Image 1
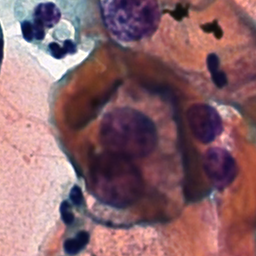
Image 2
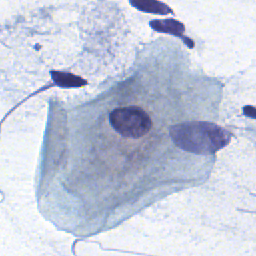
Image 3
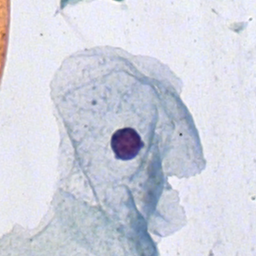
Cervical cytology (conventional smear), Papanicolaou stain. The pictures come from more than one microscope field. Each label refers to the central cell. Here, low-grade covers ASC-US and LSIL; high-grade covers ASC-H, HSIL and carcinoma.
Image 1: atypical or low-grade squamous change (ASC-US or LSIL)
Image 2: negative (NILM)
Image 3: negative (NILM)